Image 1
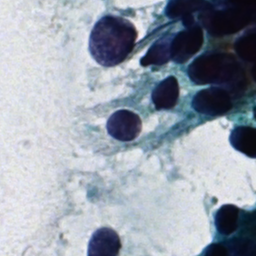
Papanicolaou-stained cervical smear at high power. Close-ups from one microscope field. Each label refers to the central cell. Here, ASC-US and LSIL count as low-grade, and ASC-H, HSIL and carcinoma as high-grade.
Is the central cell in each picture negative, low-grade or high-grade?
Interpretation: high-grade (ASC-H or worse).
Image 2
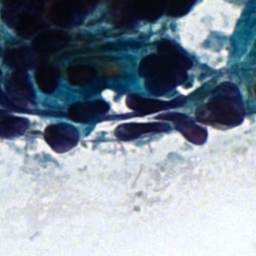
Classified as high-grade (ASC-H or worse).
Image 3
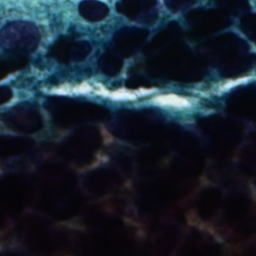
Seen here: high-grade (ASC-H or worse).